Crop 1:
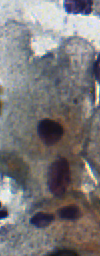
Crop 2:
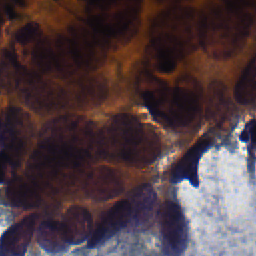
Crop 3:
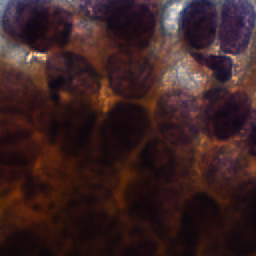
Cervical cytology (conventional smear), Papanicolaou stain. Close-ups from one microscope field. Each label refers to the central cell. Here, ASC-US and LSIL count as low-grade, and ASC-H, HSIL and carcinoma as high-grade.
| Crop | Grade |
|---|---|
| 1 | negative for intraepithelial lesion or malignancy (NILM) |
| 2 | high-grade squamous abnormality (ASC-H, HSIL or carcinoma) |
| 3 | high-grade squamous abnormality (ASC-H, HSIL or carcinoma) |